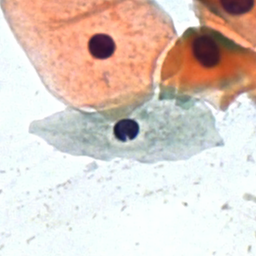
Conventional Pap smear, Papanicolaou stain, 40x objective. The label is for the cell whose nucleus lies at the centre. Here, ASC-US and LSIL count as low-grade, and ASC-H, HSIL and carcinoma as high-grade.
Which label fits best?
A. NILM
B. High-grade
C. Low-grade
A. NILM